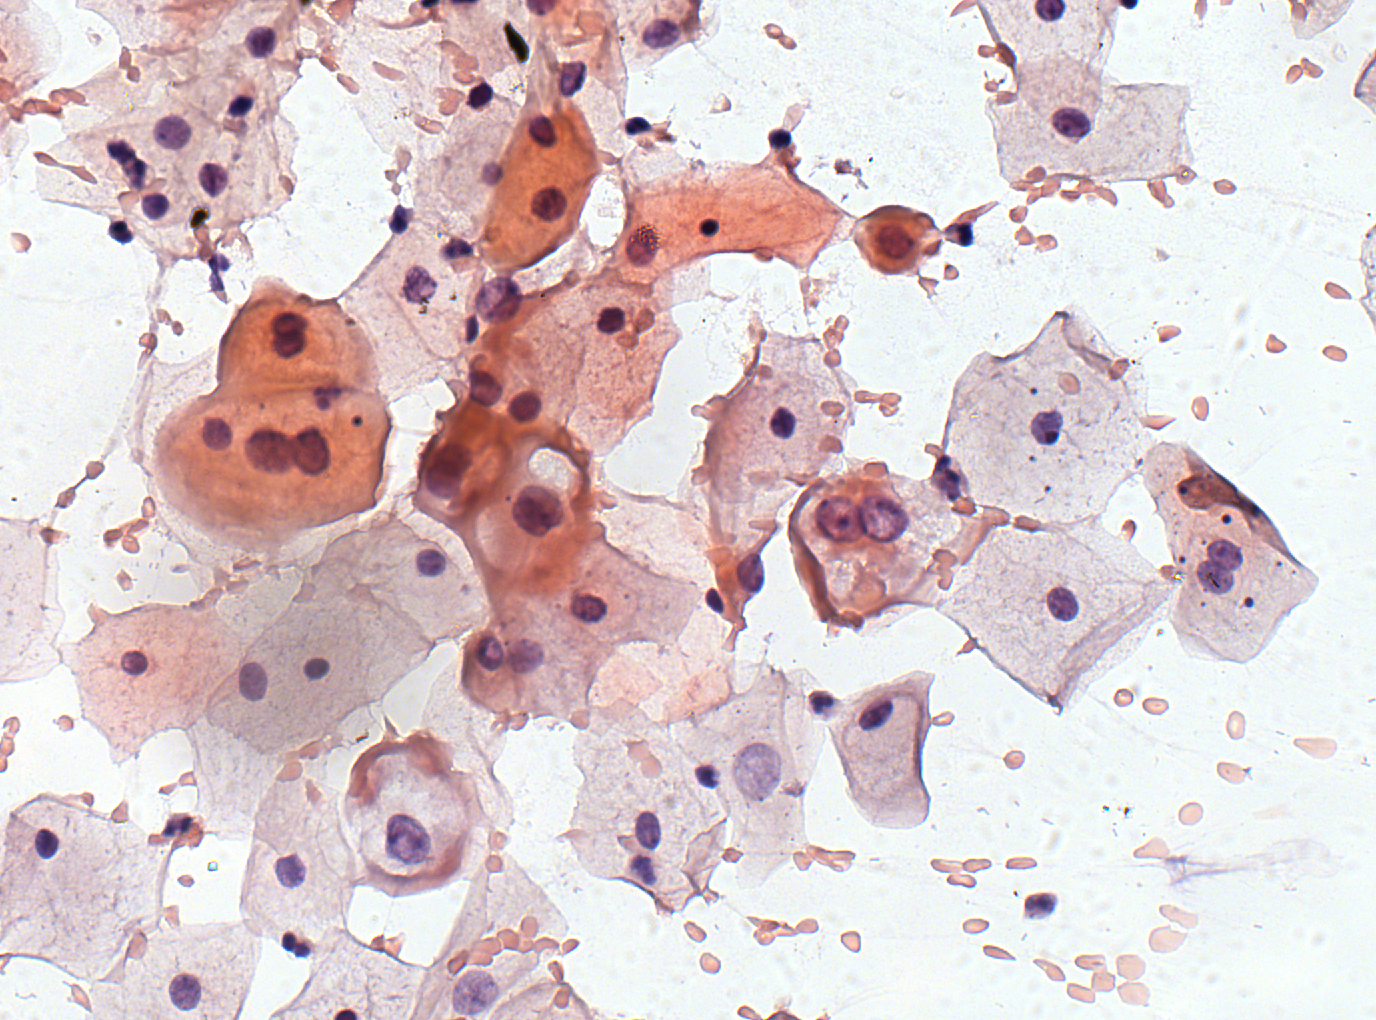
Conventional Pap smear, Papanicolaou stain, 40x objective.
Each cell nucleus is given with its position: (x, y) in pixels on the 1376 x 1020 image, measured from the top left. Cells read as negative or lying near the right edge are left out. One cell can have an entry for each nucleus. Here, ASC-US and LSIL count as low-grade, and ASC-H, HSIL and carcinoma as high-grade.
Low-grade at (498, 300)
Low-grade at (321, 446)
Low-grade at (269, 447)
Low-grade at (450, 466)
Low-grade at (448, 476)
Low-grade at (539, 509)
Low-grade at (882, 515)
Low-grade at (532, 519)
Low-grade at (843, 523)
Low-grade at (1226, 549)
Low-grade at (1213, 575)
Low-grade at (756, 775)
Low-grade at (398, 836)
Most severe finding listed: low-grade range, ASC-US to LSIL.